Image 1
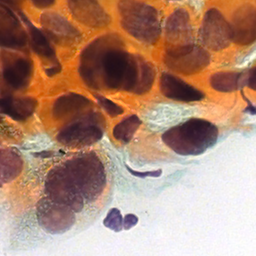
Papanicolaou-stained cervical smear at high power.
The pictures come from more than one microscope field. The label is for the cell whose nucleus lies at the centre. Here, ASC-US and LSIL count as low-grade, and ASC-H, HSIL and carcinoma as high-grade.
Seen here: high-grade (ASC-H or worse).
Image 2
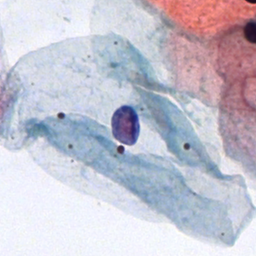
Interpretation: negative for intraepithelial lesion or malignancy (NILM).
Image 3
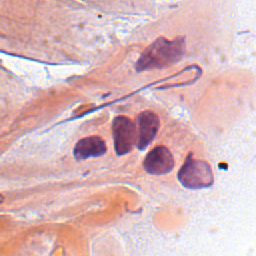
Seen here: negative for intraepithelial lesion or malignancy (NILM).
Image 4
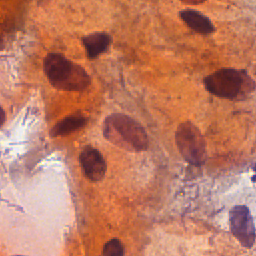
Classified as negative for intraepithelial lesion or malignancy (NILM).
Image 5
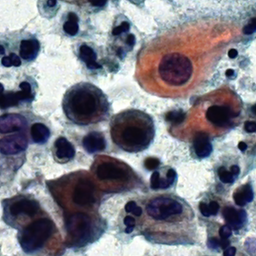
Seen here: high-grade (ASC-H or worse).
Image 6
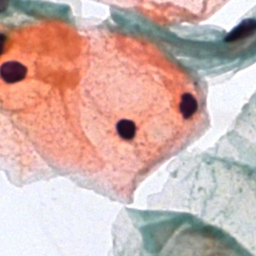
Negative for intraepithelial lesion or malignancy (NILM).